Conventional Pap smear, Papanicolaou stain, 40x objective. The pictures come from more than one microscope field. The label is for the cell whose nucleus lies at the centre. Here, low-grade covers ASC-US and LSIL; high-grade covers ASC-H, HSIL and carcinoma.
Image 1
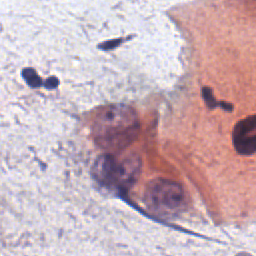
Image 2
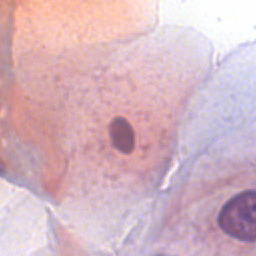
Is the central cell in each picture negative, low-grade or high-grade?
Image 1: low-grade range, ASC-US to LSIL
Image 2: negative (NILM)